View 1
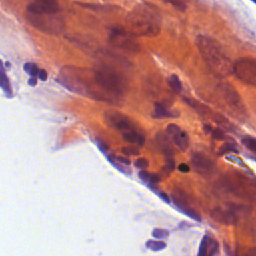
Papanicolaou-stained cervical smear at high power.
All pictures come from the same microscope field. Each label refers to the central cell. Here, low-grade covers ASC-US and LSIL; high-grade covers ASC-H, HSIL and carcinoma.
{"grade": "low-grade"}
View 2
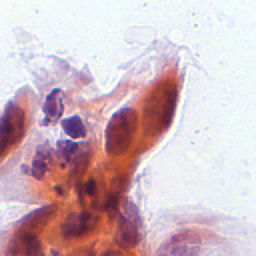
{"grade": "low-grade"}